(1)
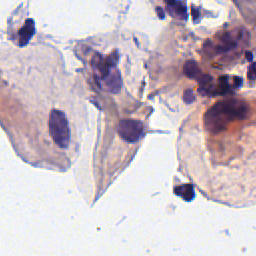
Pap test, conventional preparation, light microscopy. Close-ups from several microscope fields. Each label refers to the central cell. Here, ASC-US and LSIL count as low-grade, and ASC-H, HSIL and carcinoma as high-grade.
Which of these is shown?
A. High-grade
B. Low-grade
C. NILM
C. NILM
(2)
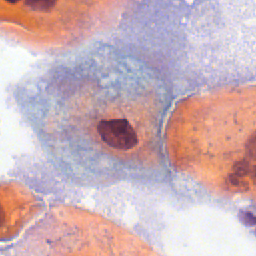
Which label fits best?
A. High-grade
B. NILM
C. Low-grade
B. NILM
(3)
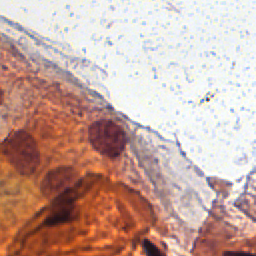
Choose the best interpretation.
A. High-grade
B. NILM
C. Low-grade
B. NILM